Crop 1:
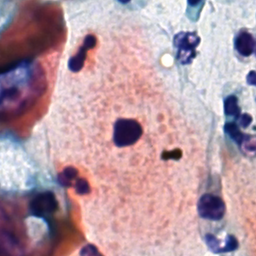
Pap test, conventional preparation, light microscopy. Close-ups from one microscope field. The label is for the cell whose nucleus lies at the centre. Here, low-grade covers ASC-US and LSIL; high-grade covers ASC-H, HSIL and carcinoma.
Grade: negative for intraepithelial lesion or malignancy (NILM)
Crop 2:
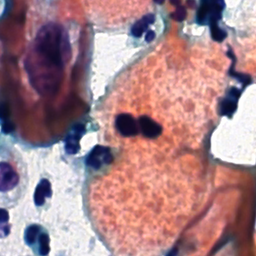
Grade: negative for intraepithelial lesion or malignancy (NILM)
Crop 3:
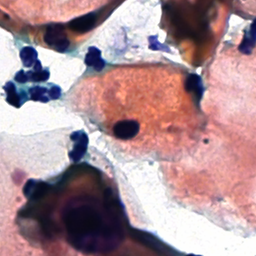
Grade: negative for intraepithelial lesion or malignancy (NILM)
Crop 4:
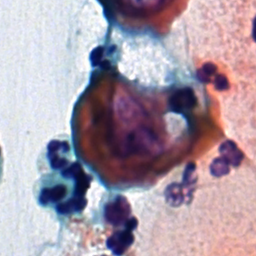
Grade: low-grade (ASC-US or LSIL)